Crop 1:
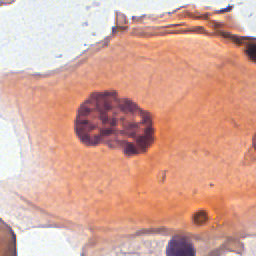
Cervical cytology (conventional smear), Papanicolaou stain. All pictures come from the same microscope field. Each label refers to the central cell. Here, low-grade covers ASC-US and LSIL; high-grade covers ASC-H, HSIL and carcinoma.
Grade: low-grade
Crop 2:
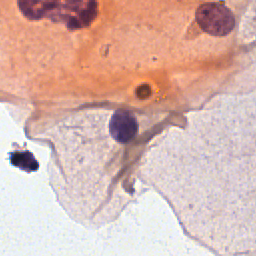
Grade: negative (NILM)
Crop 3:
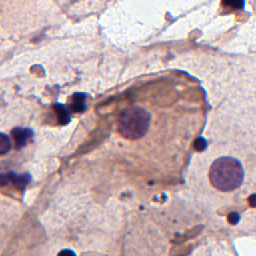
Grade: negative (NILM)